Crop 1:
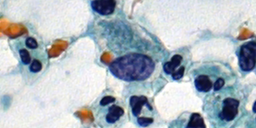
Papanicolaou-stained cervical smear at high power.
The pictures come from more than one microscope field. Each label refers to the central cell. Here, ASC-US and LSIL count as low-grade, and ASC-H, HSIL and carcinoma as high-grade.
{"grade": "low-grade"}
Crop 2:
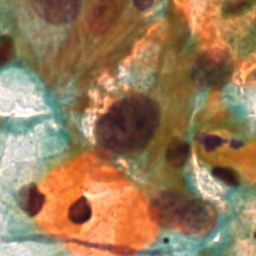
{"grade": "low-grade"}
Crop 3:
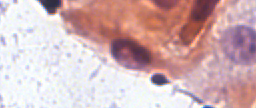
{"grade": "low-grade"}
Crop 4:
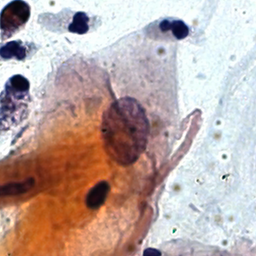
{"grade": "low-grade"}